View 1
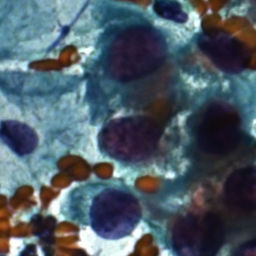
Conventional Pap smear, Papanicolaou stain, 40x objective.
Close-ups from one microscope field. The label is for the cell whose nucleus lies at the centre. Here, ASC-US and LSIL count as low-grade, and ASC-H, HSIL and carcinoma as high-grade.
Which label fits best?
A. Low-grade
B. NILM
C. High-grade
C. High-grade
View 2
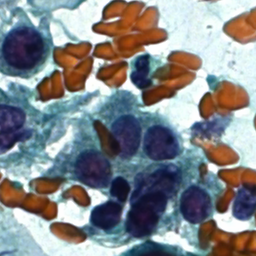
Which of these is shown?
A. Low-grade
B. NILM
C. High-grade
B. NILM
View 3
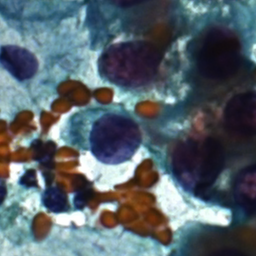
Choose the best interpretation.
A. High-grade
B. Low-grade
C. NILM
A. High-grade